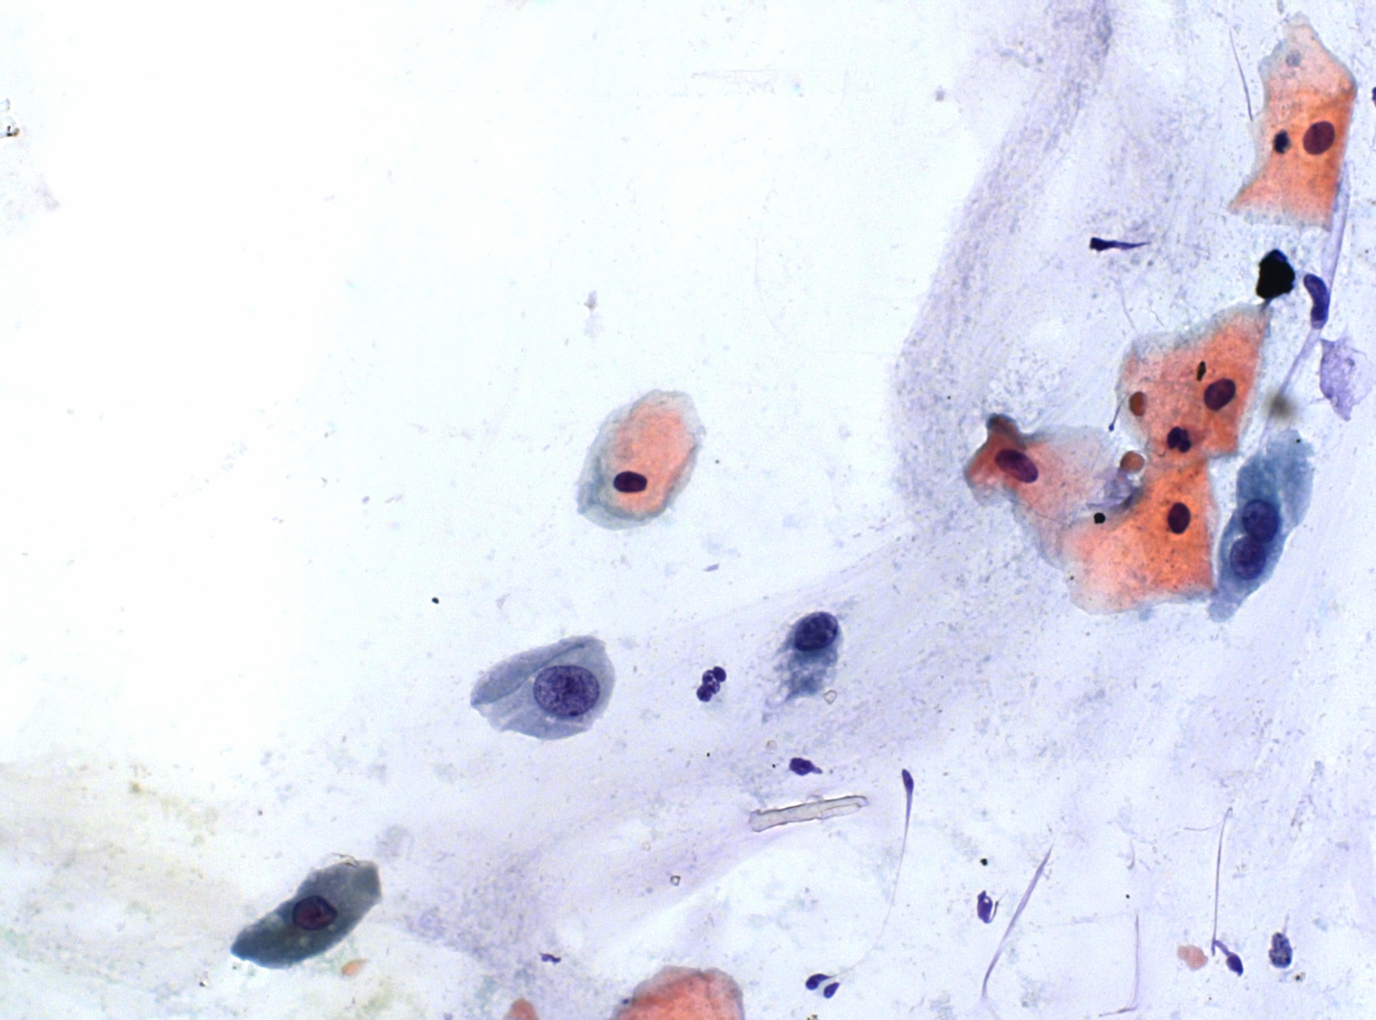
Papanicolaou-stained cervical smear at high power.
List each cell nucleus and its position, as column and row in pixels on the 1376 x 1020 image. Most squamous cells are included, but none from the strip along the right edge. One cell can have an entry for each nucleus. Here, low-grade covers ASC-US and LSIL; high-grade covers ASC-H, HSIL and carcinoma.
- column 1222, row 392: NILM
- column 1018, row 466: NILM
- column 630, row 482: NILM
- column 1183, row 519: NILM
- column 1262, row 519: NILM
- column 1248, row 557: NILM
- column 816, row 627: NILM
- column 570, row 690: low-grade
- column 312, row 915: NILM
Highest grade among these cells: atypical or low-grade squamous change (ASC-US or LSIL).